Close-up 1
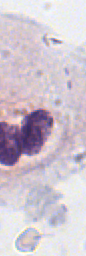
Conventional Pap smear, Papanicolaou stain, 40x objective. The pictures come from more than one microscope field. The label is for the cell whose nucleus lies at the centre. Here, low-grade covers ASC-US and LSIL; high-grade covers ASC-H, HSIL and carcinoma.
Interpretation: low-grade (ASC-US or LSIL).
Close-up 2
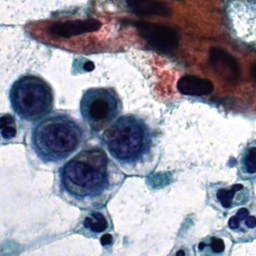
Read as high-grade.
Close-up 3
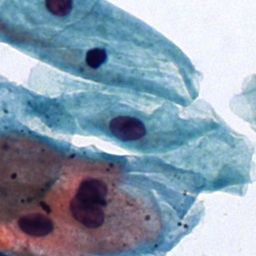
Read as NILM.
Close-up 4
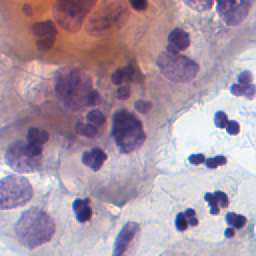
Read as low-grade (ASC-US or LSIL).